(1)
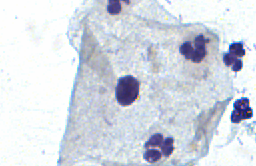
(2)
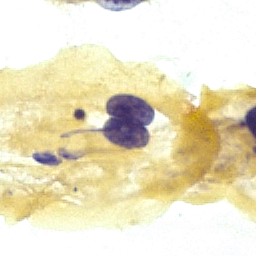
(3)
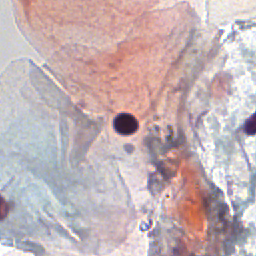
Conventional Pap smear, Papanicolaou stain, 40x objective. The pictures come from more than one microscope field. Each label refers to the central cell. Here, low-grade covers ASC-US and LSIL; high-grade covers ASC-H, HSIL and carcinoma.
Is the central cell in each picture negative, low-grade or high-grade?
Image 1: negative for intraepithelial lesion or malignancy (NILM)
Image 2: atypical or low-grade squamous change (ASC-US or LSIL)
Image 3: negative for intraepithelial lesion or malignancy (NILM)